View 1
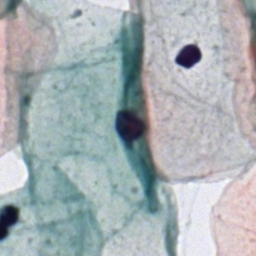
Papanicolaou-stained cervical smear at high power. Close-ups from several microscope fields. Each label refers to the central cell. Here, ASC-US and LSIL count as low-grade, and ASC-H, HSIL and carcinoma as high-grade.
Negative for intraepithelial lesion or malignancy (NILM).
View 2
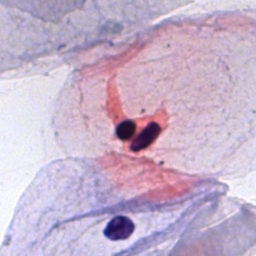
Classified as negative for intraepithelial lesion or malignancy (NILM).
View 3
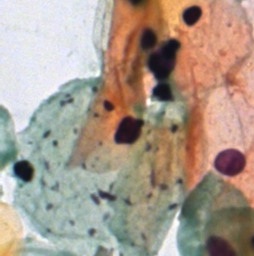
Classified as negative for intraepithelial lesion or malignancy (NILM).
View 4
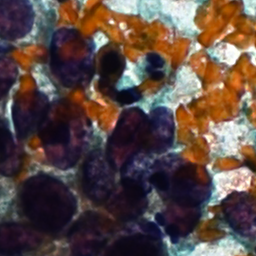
High-grade range, ASC-H to squamous cell carcinoma.
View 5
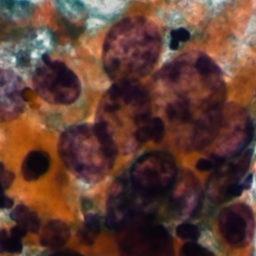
Seen here: high-grade range, ASC-H to squamous cell carcinoma.